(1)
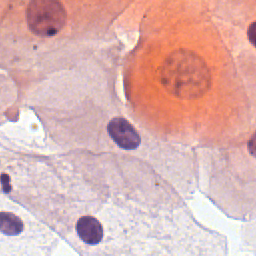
Pap test, conventional preparation, light microscopy.
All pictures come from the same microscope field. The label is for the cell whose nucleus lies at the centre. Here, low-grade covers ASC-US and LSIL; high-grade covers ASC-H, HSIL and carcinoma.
Grade: negative (NILM)
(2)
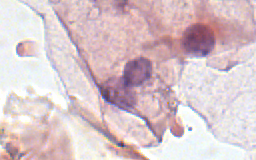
Grade: negative (NILM)